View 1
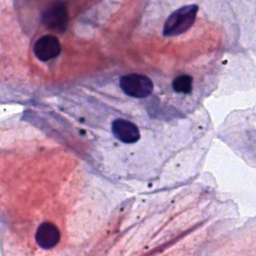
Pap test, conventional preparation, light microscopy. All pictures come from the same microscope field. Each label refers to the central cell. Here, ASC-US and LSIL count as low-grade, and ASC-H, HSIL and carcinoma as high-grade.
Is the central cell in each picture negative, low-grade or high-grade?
Read as NILM.
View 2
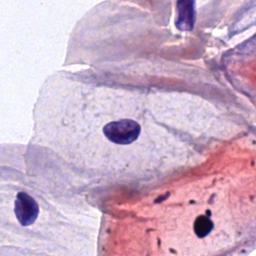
Classified as NILM.
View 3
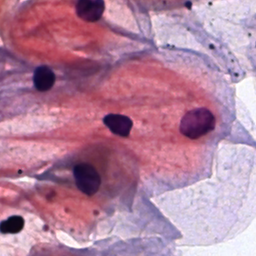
Interpretation: NILM.
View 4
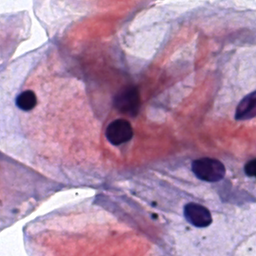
Classified as NILM.
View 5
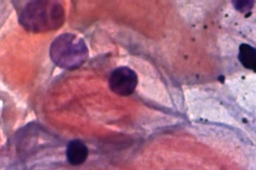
Seen here: NILM.
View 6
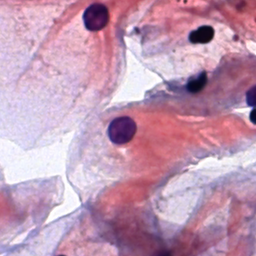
Interpretation: NILM.
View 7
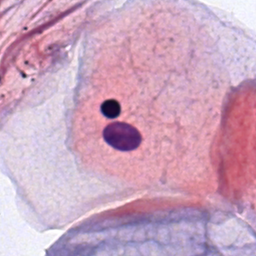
Interpretation: NILM.
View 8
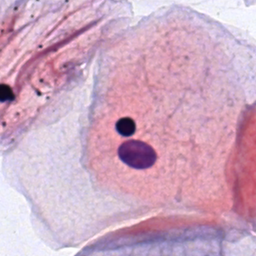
Classified as NILM.